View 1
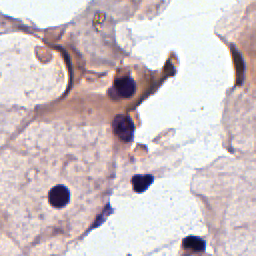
Conventional Pap smear, Papanicolaou stain, 40x objective.
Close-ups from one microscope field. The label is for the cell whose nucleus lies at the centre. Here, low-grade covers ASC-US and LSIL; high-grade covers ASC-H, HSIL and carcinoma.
Classified as NILM.
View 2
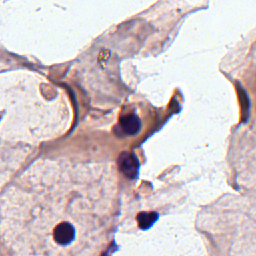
Interpretation: NILM.
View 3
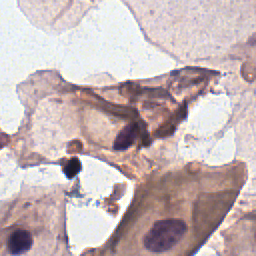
NILM.
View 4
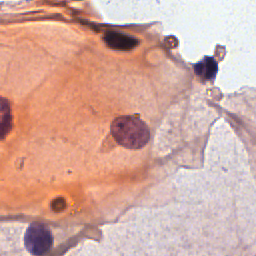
Seen here: NILM.
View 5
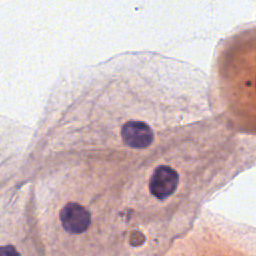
Classified as NILM.
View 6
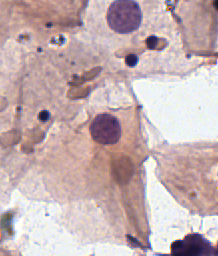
Seen here: NILM.
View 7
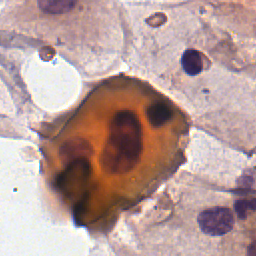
Interpretation: low-grade.
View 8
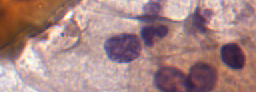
Classified as NILM.